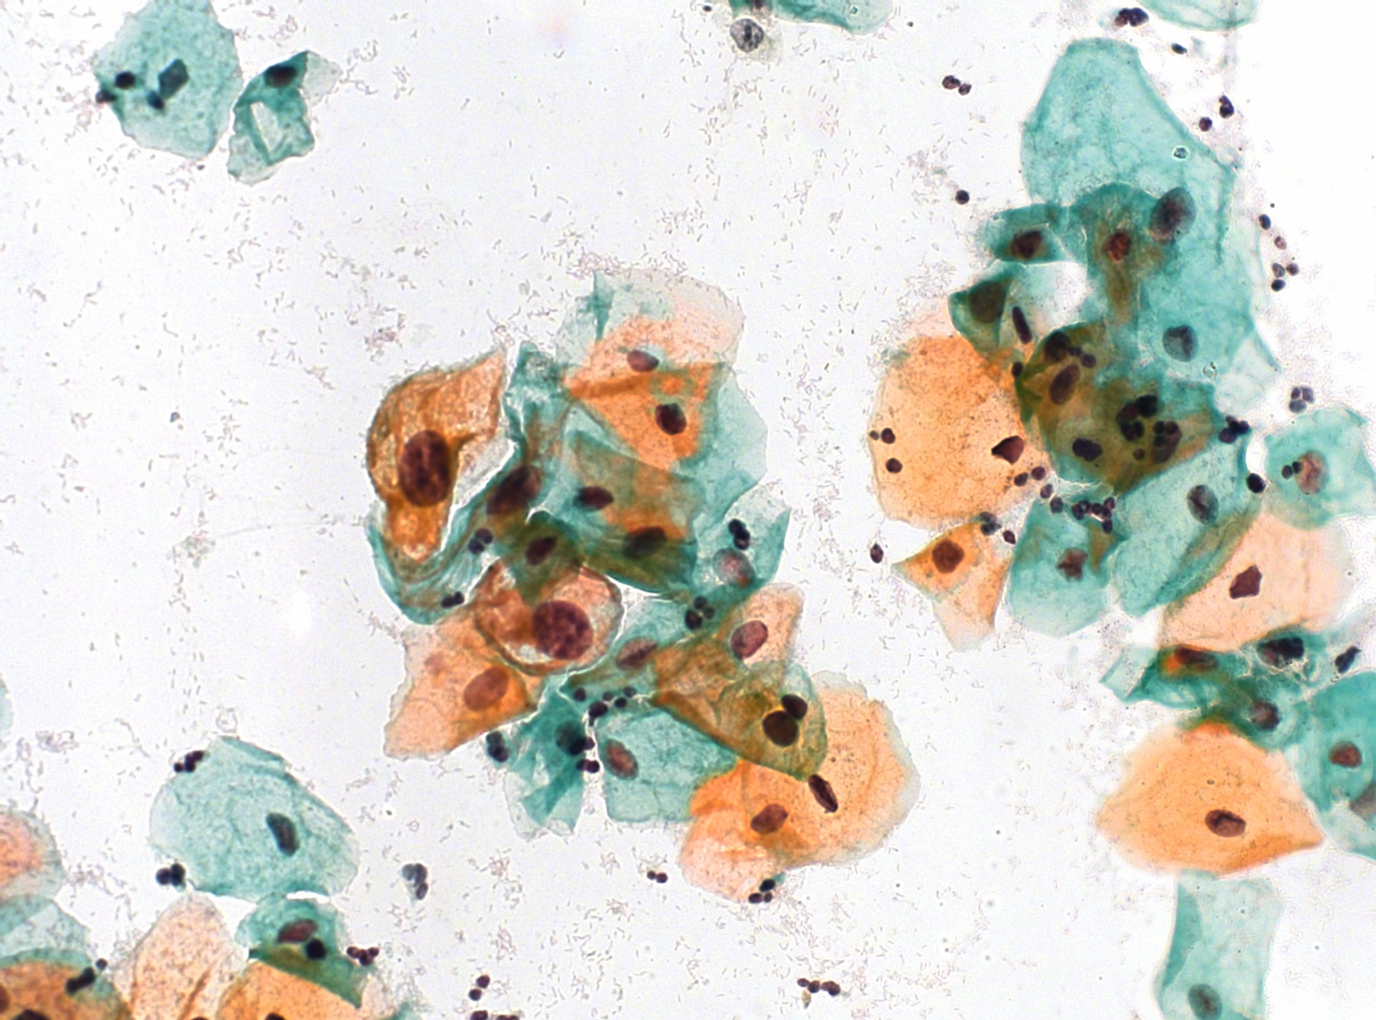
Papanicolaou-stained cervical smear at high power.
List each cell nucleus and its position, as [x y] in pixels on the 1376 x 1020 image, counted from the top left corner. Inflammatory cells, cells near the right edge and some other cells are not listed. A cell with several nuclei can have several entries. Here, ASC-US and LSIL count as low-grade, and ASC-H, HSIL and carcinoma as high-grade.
Atypical or low-grade squamous change (ASC-US or LSIL): [426 467]; [518 487]; [565 625]
Negative for intraepithelial lesion or malignancy (NILM): [282 74]; [127 79]; [1168 212]; [1032 242]; [1114 245]; [989 300]; [1053 340]; [1180 342]; [643 361]; [1063 381]; [675 415]; [1168 445]; [1013 446]; [592 495]; [1199 501]; [639 538]; [538 545]; [944 554]; [1075 561]; [735 566]; [1249 582]; [747 639]; [638 648]; [1192 652]; [483 685]; [798 705]; [1266 716]; [777 724]; [567 731]; [614 755]; [825 790]; [767 814]; [1227 820]; [285 830]; [300 923]; [1205 1004]
Highest grade among these cells: atypical or low-grade squamous change (ASC-US or LSIL).